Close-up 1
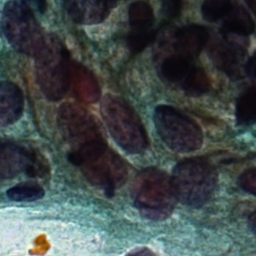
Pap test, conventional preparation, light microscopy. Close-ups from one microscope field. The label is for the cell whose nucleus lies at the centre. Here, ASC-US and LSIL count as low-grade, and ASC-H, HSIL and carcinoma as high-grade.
Classified as high-grade squamous abnormality (ASC-H, HSIL or carcinoma).
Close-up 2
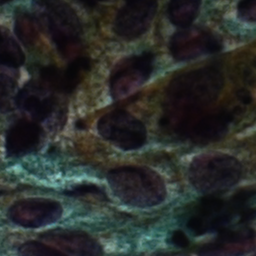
Classified as high-grade squamous abnormality (ASC-H, HSIL or carcinoma).
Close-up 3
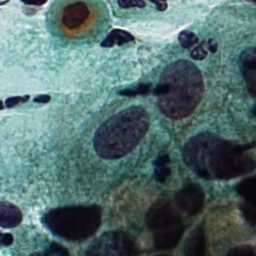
Interpretation: high-grade squamous abnormality (ASC-H, HSIL or carcinoma).